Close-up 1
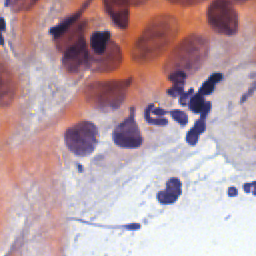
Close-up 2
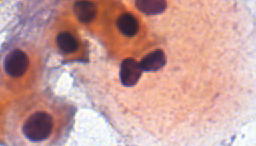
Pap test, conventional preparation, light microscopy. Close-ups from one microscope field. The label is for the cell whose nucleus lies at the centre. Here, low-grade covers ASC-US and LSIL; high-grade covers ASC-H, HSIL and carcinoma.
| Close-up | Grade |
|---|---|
| 1 | negative for intraepithelial lesion or malignancy (NILM) |
| 2 | negative for intraepithelial lesion or malignancy (NILM) |